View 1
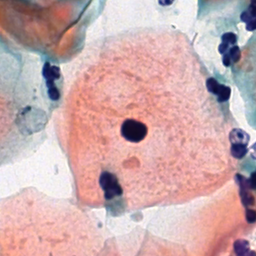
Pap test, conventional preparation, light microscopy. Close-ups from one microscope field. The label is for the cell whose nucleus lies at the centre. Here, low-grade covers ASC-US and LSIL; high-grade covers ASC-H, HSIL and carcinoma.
Grade: negative for intraepithelial lesion or malignancy (NILM)
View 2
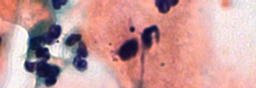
Grade: negative for intraepithelial lesion or malignancy (NILM)
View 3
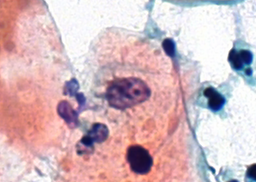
Grade: negative for intraepithelial lesion or malignancy (NILM)